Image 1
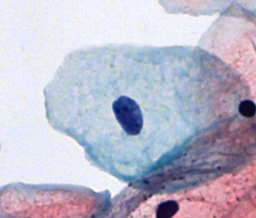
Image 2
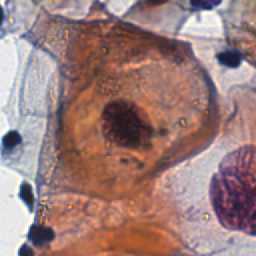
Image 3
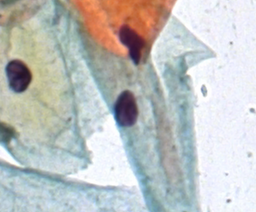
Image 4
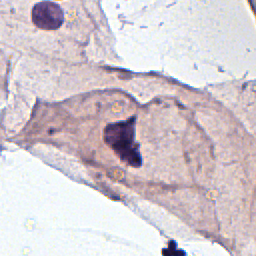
Papanicolaou-stained cervical smear at high power.
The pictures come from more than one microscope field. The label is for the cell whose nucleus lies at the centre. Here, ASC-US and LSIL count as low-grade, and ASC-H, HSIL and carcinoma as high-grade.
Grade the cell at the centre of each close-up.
Image 1: negative (NILM)
Image 2: low-grade
Image 3: negative (NILM)
Image 4: negative (NILM)